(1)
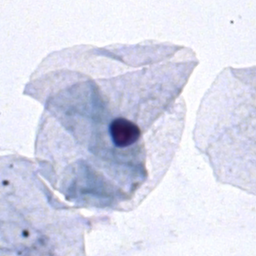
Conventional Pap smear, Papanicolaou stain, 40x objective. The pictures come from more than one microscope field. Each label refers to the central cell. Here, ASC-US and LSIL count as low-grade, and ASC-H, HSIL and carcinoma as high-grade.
Classified as NILM.
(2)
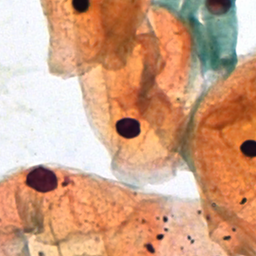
Classified as NILM.
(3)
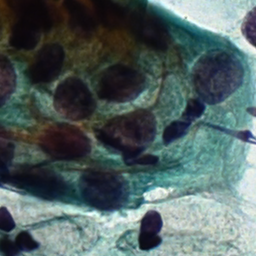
Seen here: high-grade range, ASC-H to squamous cell carcinoma.
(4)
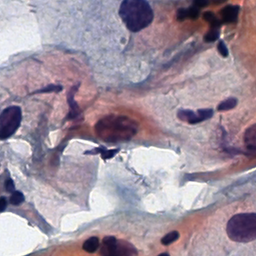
Classified as NILM.
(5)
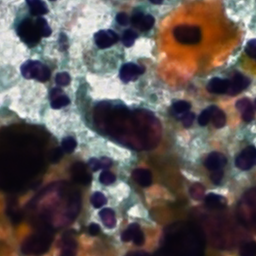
Interpretation: high-grade range, ASC-H to squamous cell carcinoma.
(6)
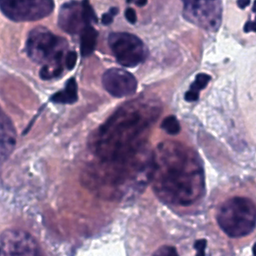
Seen here: atypical or low-grade squamous change (ASC-US or LSIL).